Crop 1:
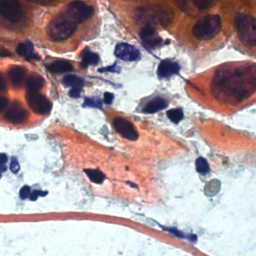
Conventional Pap smear, Papanicolaou stain, 40x objective.
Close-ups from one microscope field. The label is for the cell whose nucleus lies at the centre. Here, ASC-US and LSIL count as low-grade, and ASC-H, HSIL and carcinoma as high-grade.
Seen here: negative (NILM).
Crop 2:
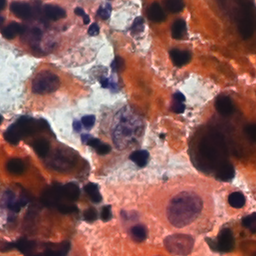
High-grade range, ASC-H to squamous cell carcinoma.
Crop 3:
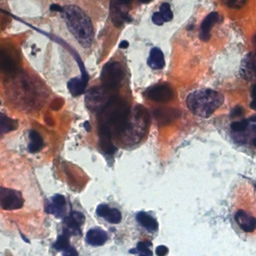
Interpretation: high-grade range, ASC-H to squamous cell carcinoma.
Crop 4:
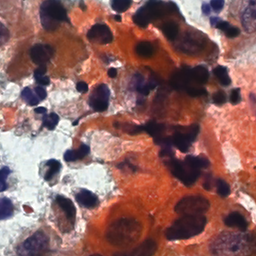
Classified as high-grade range, ASC-H to squamous cell carcinoma.
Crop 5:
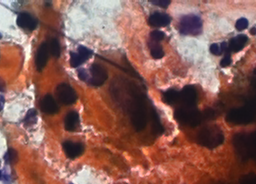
Seen here: low-grade.